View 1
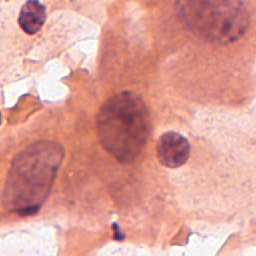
Conventional Pap smear, Papanicolaou stain, 40x objective.
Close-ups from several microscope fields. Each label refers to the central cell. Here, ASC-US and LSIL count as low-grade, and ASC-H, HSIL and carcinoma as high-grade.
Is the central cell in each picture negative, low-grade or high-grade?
Interpretation: atypical or low-grade squamous change (ASC-US or LSIL).
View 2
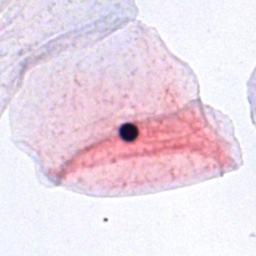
Classified as NILM.
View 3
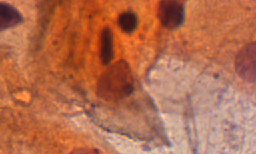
NILM.
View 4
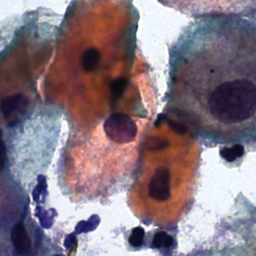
Classified as NILM.
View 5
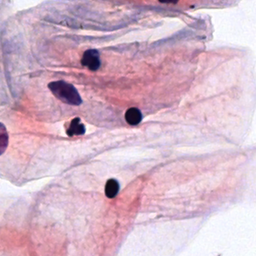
Interpretation: NILM.